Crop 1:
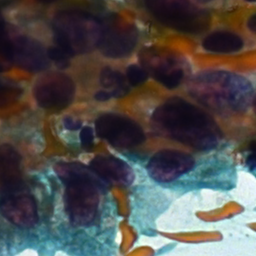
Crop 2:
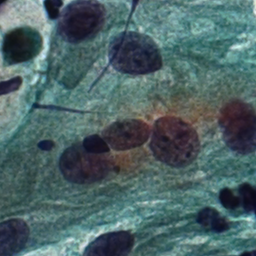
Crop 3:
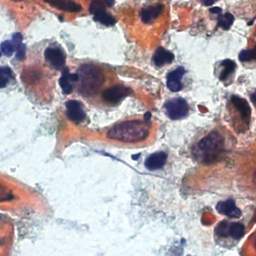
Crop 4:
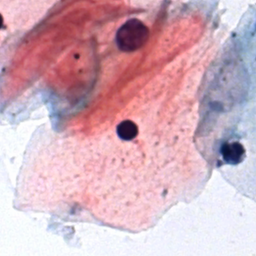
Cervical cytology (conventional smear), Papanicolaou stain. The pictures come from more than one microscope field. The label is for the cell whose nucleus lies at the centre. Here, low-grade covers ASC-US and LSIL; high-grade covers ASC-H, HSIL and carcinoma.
Crop 1: high-grade (ASC-H or worse)
Crop 2: atypical or low-grade squamous change (ASC-US or LSIL)
Crop 3: high-grade (ASC-H or worse)
Crop 4: negative for intraepithelial lesion or malignancy (NILM)